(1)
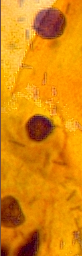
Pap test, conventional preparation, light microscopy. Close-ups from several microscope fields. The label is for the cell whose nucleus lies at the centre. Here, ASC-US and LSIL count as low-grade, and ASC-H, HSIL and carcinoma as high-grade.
Grade: negative for intraepithelial lesion or malignancy (NILM)
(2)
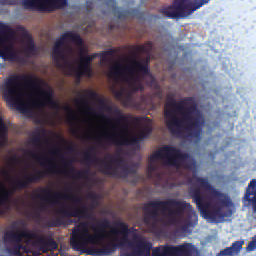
Grade: high-grade range, ASC-H to squamous cell carcinoma
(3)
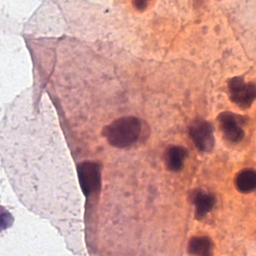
Grade: negative for intraepithelial lesion or malignancy (NILM)